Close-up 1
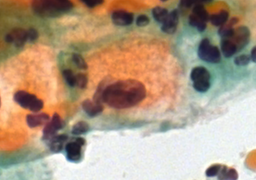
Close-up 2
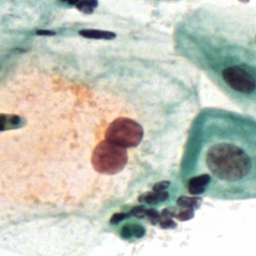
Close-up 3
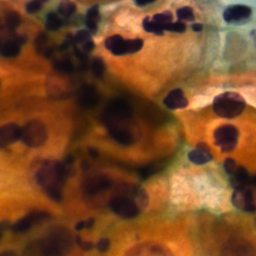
Pap test, conventional preparation, light microscopy.
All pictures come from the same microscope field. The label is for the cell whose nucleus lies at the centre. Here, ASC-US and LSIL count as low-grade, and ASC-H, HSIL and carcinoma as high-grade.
Close-up 1: negative for intraepithelial lesion or malignancy (NILM)
Close-up 2: negative for intraepithelial lesion or malignancy (NILM)
Close-up 3: negative for intraepithelial lesion or malignancy (NILM)